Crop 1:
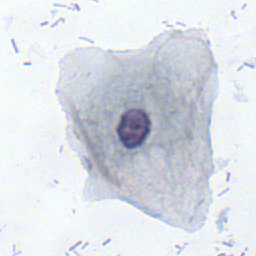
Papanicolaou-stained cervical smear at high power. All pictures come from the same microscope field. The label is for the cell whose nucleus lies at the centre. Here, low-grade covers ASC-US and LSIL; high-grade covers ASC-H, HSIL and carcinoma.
Grade: NILM
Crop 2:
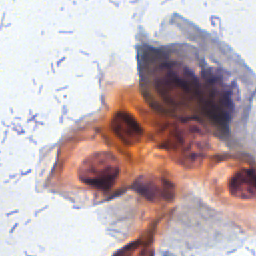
Grade: low-grade (ASC-US or LSIL)
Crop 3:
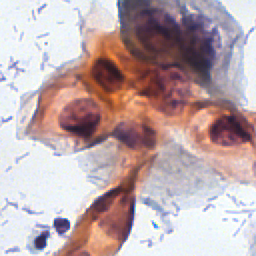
Grade: low-grade (ASC-US or LSIL)
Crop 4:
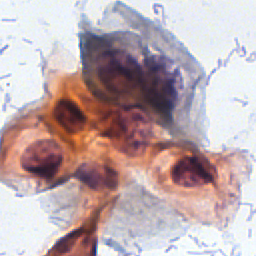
Grade: low-grade (ASC-US or LSIL)